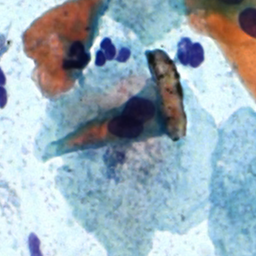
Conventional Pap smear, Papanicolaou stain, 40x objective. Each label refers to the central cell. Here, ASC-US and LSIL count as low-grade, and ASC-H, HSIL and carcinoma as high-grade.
Interpretation: NILM.